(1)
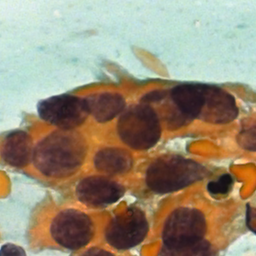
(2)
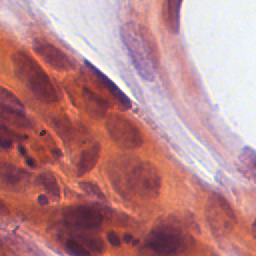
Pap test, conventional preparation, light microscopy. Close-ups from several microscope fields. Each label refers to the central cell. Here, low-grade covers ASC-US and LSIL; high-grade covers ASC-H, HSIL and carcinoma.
Image 1: high-grade squamous abnormality (ASC-H, HSIL or carcinoma)
Image 2: atypical or low-grade squamous change (ASC-US or LSIL)